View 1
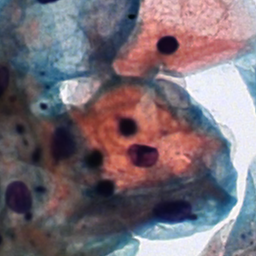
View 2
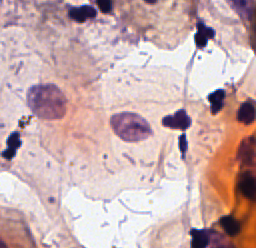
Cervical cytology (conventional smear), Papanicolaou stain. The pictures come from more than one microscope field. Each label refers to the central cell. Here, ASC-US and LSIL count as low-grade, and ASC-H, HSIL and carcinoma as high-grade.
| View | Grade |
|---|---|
| 1 | negative (NILM) |
| 2 | negative (NILM) |